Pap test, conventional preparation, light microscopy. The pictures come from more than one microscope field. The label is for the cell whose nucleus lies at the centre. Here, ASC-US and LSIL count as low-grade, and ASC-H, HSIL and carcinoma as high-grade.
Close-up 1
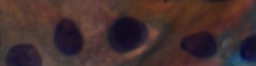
Classified as negative (NILM).
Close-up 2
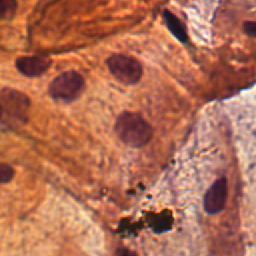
Interpretation: negative (NILM).
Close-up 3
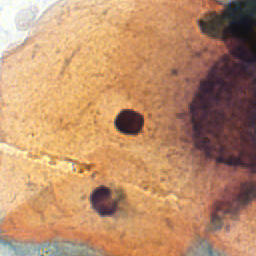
Read as negative (NILM).
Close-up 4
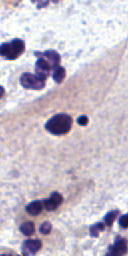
Interpretation: negative (NILM).
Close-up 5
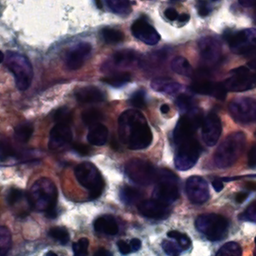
Read as high-grade squamous abnormality (ASC-H, HSIL or carcinoma).
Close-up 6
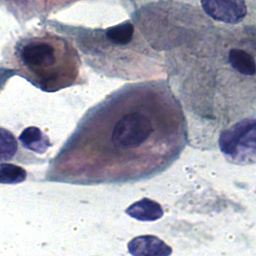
Low-grade.